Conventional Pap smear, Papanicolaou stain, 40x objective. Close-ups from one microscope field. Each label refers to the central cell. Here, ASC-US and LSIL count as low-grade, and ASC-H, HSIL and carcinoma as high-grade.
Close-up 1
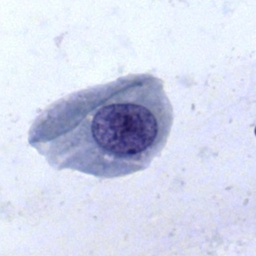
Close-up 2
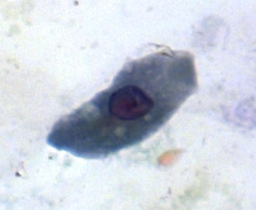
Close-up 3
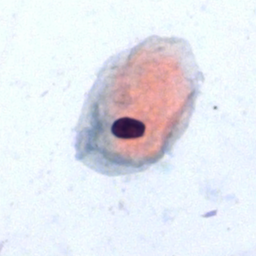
Close-up 1: low-grade
Close-up 2: negative for intraepithelial lesion or malignancy (NILM)
Close-up 3: negative for intraepithelial lesion or malignancy (NILM)